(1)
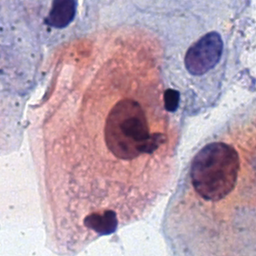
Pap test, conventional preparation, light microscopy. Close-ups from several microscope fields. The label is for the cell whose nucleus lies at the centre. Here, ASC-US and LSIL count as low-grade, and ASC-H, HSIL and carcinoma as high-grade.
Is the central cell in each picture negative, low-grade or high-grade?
Seen here: atypical or low-grade squamous change (ASC-US or LSIL).
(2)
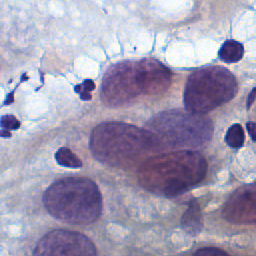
Read as high-grade squamous abnormality (ASC-H, HSIL or carcinoma).
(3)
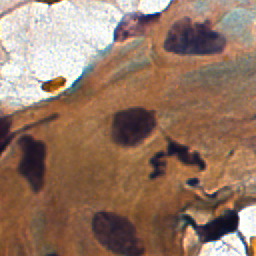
Classified as atypical or low-grade squamous change (ASC-US or LSIL).
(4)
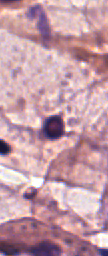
Read as NILM.